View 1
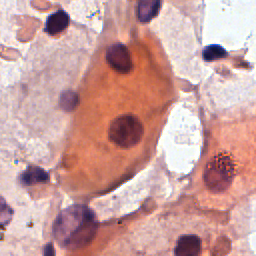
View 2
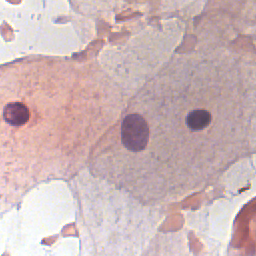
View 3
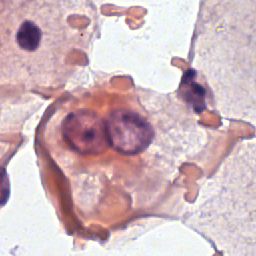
Cervical cytology (conventional smear), Papanicolaou stain.
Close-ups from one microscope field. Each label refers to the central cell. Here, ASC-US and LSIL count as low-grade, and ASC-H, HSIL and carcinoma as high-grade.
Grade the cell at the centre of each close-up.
View 1: negative for intraepithelial lesion or malignancy (NILM)
View 2: negative for intraepithelial lesion or malignancy (NILM)
View 3: atypical or low-grade squamous change (ASC-US or LSIL)